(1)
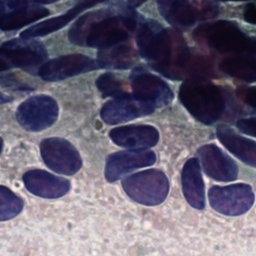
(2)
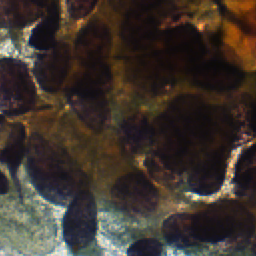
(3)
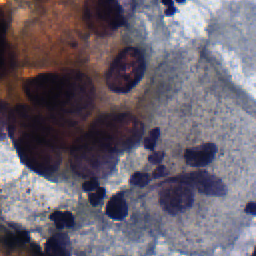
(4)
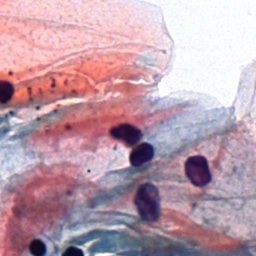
Conventional Pap smear, Papanicolaou stain, 40x objective.
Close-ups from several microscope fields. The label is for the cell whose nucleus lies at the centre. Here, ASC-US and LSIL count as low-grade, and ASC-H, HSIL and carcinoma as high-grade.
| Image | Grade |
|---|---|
| 1 | high-grade squamous abnormality (ASC-H, HSIL or carcinoma) |
| 2 | high-grade squamous abnormality (ASC-H, HSIL or carcinoma) |
| 3 | high-grade squamous abnormality (ASC-H, HSIL or carcinoma) |
| 4 | negative for intraepithelial lesion or malignancy (NILM) |